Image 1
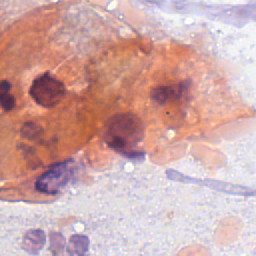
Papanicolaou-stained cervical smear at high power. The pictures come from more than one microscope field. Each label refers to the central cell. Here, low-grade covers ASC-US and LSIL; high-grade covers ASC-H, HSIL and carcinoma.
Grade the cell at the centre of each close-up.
Read as negative for intraepithelial lesion or malignancy (NILM).
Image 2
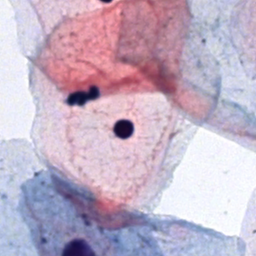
Negative for intraepithelial lesion or malignancy (NILM).
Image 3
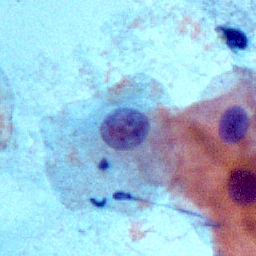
Interpretation: negative for intraepithelial lesion or malignancy (NILM).
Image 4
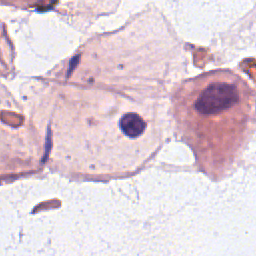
Read as negative for intraepithelial lesion or malignancy (NILM).
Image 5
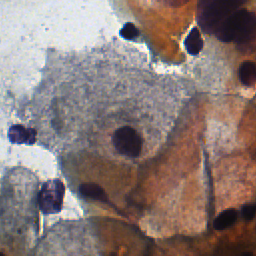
Seen here: negative for intraepithelial lesion or malignancy (NILM).
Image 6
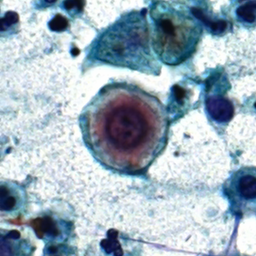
High-grade squamous abnormality (ASC-H, HSIL or carcinoma).
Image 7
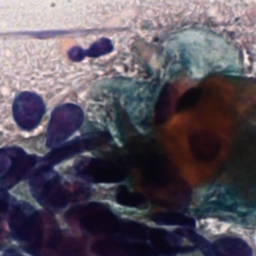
Seen here: high-grade squamous abnormality (ASC-H, HSIL or carcinoma).
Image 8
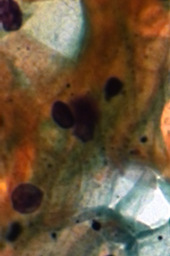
Classified as negative for intraepithelial lesion or malignancy (NILM).